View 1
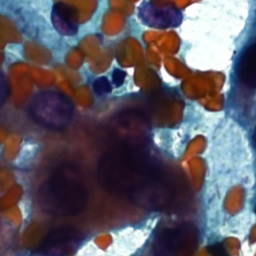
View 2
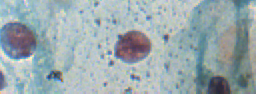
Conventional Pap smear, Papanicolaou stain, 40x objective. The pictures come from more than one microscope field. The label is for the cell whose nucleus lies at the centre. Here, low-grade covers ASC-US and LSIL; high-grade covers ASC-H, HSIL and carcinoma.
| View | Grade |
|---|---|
| 1 | high-grade (ASC-H or worse) |
| 2 | negative (NILM) |